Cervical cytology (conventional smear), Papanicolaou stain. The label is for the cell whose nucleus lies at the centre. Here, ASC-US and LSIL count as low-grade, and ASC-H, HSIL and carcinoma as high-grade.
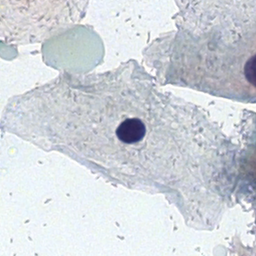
{"grade": "NILM"}